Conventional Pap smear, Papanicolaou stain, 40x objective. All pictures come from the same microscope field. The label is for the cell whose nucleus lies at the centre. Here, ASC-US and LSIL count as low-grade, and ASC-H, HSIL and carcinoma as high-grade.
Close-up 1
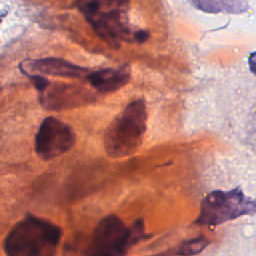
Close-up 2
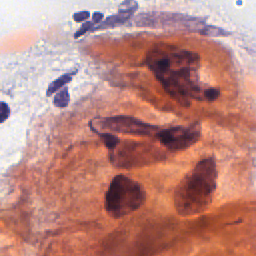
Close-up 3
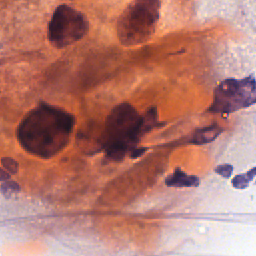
{"close-up_1": "low-grade", "close-up_2": "low-grade", "close-up_3": "low-grade"}